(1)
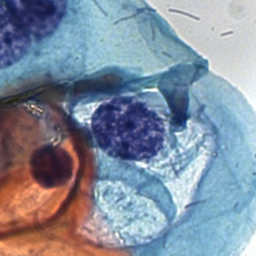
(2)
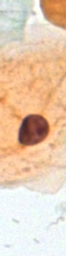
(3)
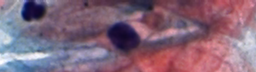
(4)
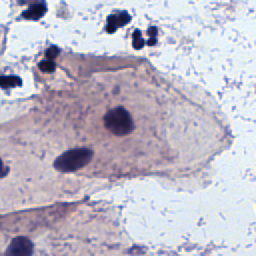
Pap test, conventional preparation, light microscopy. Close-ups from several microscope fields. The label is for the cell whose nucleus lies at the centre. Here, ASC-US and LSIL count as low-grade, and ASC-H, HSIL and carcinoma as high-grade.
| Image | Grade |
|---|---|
| 1 | low-grade |
| 2 | negative for intraepithelial lesion or malignancy (NILM) |
| 3 | negative for intraepithelial lesion or malignancy (NILM) |
| 4 | negative for intraepithelial lesion or malignancy (NILM) |